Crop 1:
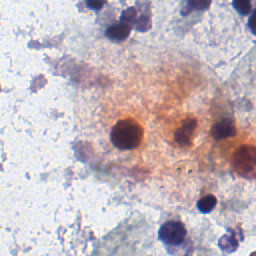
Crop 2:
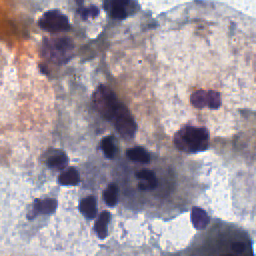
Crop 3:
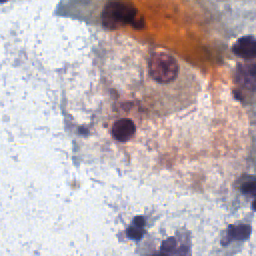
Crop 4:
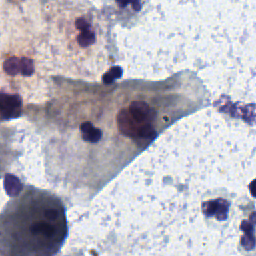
Cervical cytology (conventional smear), Papanicolaou stain.
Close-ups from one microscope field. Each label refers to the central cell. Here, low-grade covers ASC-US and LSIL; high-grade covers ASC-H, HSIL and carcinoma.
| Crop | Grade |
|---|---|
| 1 | NILM |
| 2 | NILM |
| 3 | NILM |
| 4 | NILM |